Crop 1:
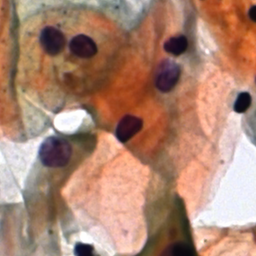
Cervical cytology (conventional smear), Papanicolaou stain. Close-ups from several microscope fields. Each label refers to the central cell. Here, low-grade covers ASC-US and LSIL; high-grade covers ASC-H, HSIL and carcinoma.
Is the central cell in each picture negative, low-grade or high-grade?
Read as NILM.
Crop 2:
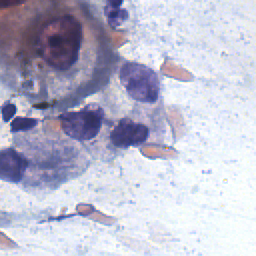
Seen here: NILM.
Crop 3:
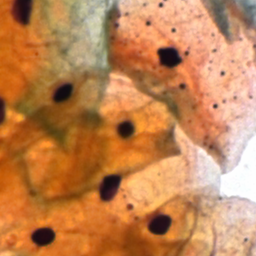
Read as NILM.
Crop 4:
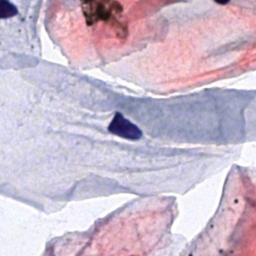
Read as NILM.